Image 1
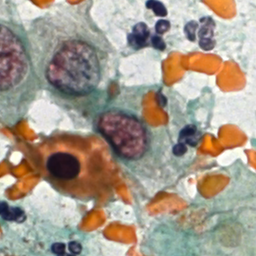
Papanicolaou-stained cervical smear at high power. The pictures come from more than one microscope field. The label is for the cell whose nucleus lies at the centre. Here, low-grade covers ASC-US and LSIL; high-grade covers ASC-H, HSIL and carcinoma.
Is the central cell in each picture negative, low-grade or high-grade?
Read as high-grade (ASC-H or worse).
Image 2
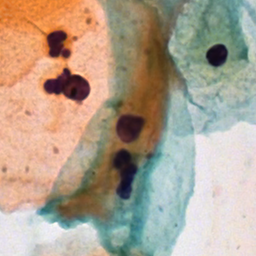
Read as NILM.
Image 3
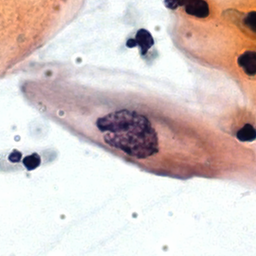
Low-grade range, ASC-US to LSIL.
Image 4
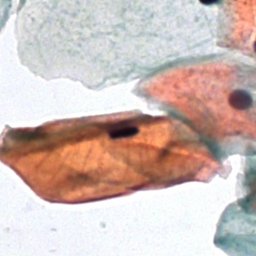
Interpretation: NILM.
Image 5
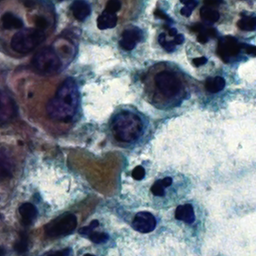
High-grade (ASC-H or worse).